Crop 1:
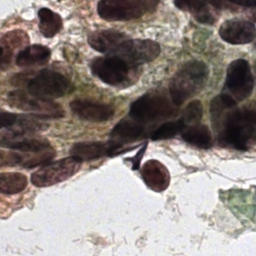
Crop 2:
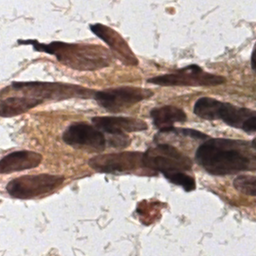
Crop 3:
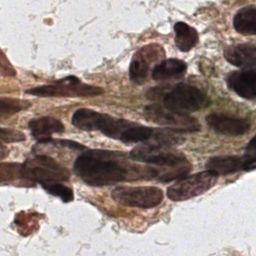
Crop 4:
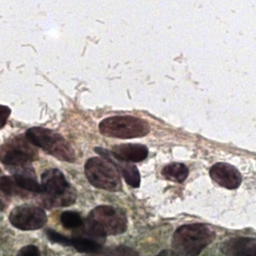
Conventional Pap smear, Papanicolaou stain, 40x objective.
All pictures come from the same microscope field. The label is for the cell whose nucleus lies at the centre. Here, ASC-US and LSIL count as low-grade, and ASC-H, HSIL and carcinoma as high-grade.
Crop 1: high-grade squamous abnormality (ASC-H, HSIL or carcinoma)
Crop 2: high-grade squamous abnormality (ASC-H, HSIL or carcinoma)
Crop 3: high-grade squamous abnormality (ASC-H, HSIL or carcinoma)
Crop 4: high-grade squamous abnormality (ASC-H, HSIL or carcinoma)